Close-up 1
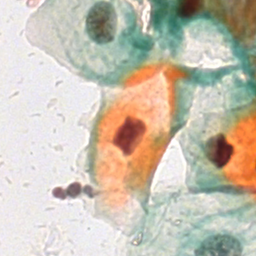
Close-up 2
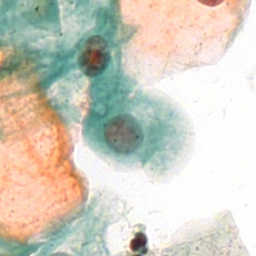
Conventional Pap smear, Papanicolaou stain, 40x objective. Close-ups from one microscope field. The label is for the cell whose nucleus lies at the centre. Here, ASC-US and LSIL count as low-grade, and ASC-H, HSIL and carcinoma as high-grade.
Close-up 1: negative for intraepithelial lesion or malignancy (NILM)
Close-up 2: negative for intraepithelial lesion or malignancy (NILM)